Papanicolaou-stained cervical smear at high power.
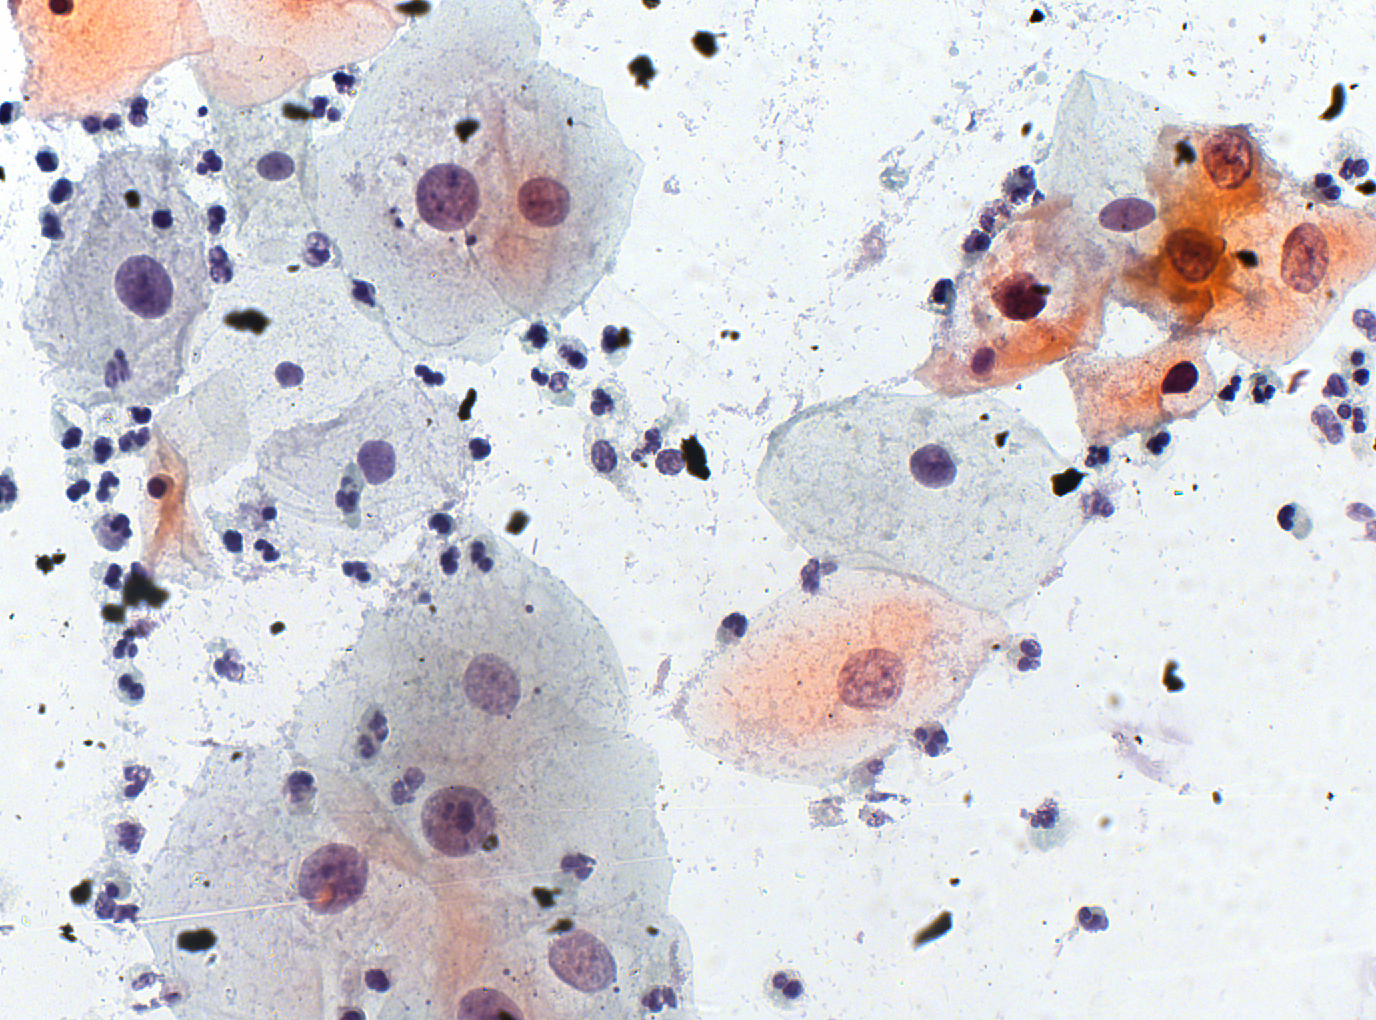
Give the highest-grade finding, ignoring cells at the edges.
Low-grade range, ASC-US to LSIL.
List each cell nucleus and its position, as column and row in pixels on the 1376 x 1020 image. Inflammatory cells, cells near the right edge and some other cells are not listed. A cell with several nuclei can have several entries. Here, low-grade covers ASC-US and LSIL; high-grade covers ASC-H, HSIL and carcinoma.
Atypical or low-grade squamous change (ASC-US or LSIL): column 1222, row 161; column 548, row 197; column 453, row 198; column 1187, row 247; column 144, row 291; column 1018, row 294; column 1184, row 384; column 874, row 677; column 492, row 683; column 462, row 819; column 325, row 879; column 584, row 959
Negative (NILM): column 64, row 1; column 279, row 160; column 1127, row 215; column 293, row 380; column 373, row 460; column 933, row 467; column 157, row 486